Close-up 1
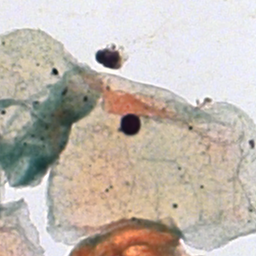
Papanicolaou-stained cervical smear at high power.
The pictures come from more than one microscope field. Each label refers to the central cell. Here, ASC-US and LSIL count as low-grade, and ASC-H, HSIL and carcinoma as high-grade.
Grade: NILM
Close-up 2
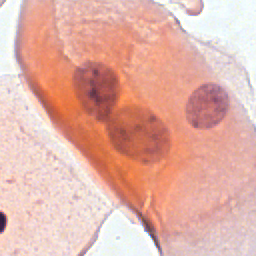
Grade: low-grade (ASC-US or LSIL)
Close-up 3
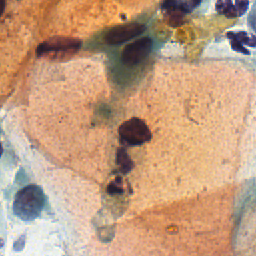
Grade: NILM
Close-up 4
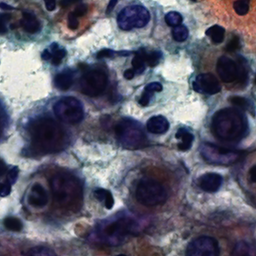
Grade: high-grade
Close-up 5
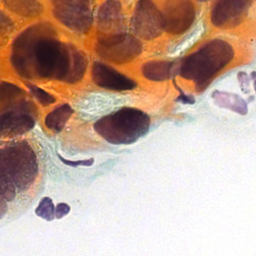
Grade: high-grade
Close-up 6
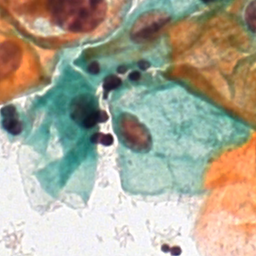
Grade: NILM
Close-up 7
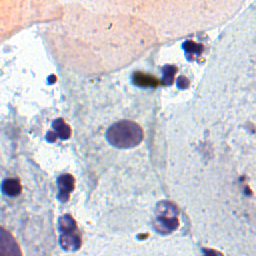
Grade: NILM
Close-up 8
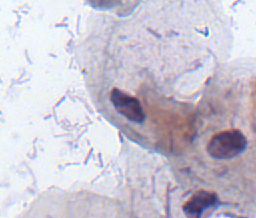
Grade: NILM